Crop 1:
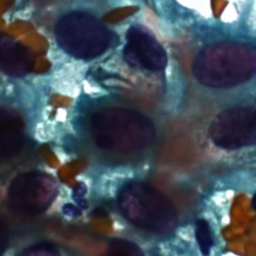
Papanicolaou-stained cervical smear at high power.
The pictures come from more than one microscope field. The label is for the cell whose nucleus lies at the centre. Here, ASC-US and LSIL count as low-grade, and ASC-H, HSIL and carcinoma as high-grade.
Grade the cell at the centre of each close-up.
Read as high-grade.
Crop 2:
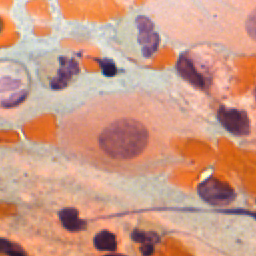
Read as NILM.
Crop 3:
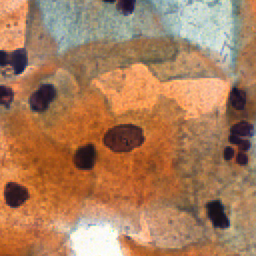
Interpretation: NILM.
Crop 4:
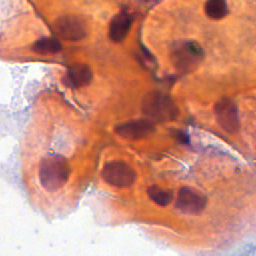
Read as NILM.